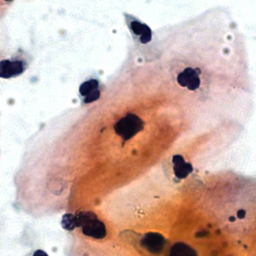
Cervical cytology (conventional smear), Papanicolaou stain.
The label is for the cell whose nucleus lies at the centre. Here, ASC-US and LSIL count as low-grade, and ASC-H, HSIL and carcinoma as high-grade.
Grade: NILM